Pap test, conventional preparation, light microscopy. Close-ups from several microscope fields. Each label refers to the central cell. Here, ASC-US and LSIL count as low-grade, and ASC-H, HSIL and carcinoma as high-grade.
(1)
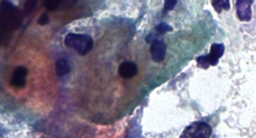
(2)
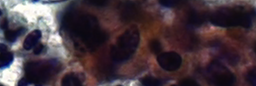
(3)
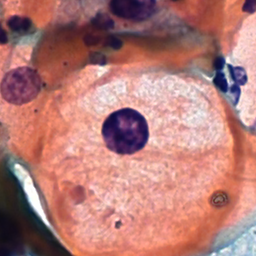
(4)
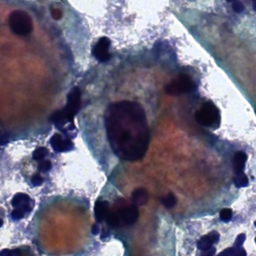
{"image_1": "NILM", "image_2": "high-grade", "image_3": "low-grade", "image_4": "low-grade"}